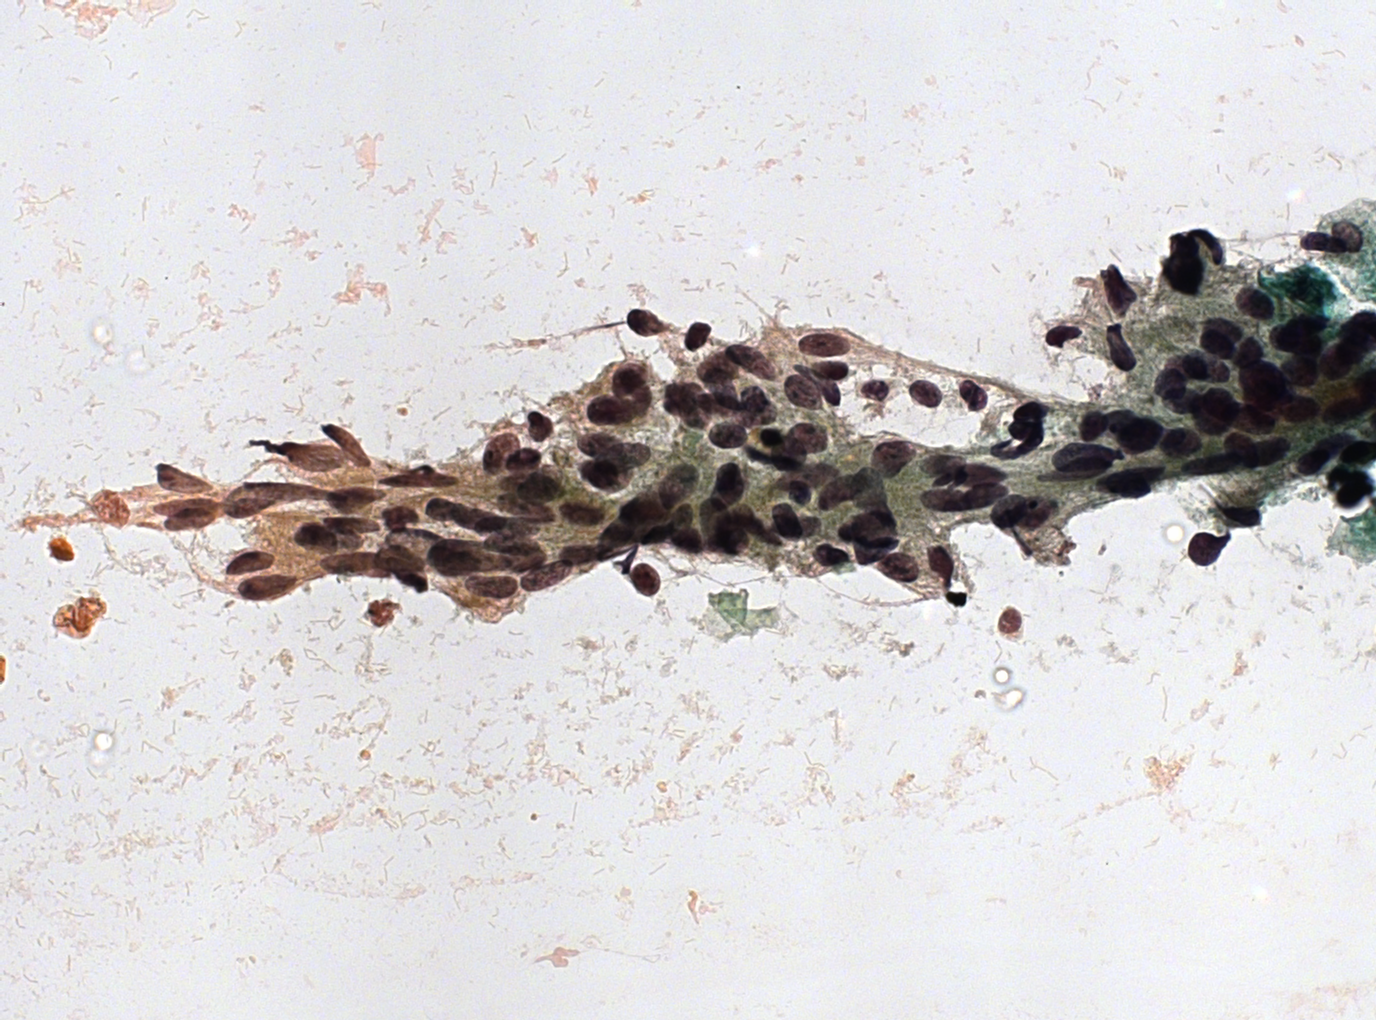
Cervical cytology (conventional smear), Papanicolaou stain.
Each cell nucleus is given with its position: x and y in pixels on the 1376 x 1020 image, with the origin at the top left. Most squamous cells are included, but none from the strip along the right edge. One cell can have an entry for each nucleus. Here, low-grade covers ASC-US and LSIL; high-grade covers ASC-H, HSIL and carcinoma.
- x=1116, y=286: high-grade
- x=641, y=317: high-grade
- x=1061, y=334: high-grade
- x=828, y=346: high-grade
- x=1218, y=349: high-grade
- x=1121, y=355: high-grade
- x=720, y=356: high-grade
- x=759, y=364: high-grade
- x=1197, y=370: high-grade
- x=825, y=374: high-grade
- x=627, y=383: high-grade
- x=825, y=383: high-grade
- x=971, y=390: high-grade
- x=731, y=394: high-grade
- x=806, y=394: high-grade
- x=932, y=398: high-grade
- x=753, y=406: high-grade
- x=692, y=415: high-grade
- x=1209, y=418: high-grade
- x=1142, y=430: high-grade
- x=605, y=442: high-grade
- x=732, y=442: high-grade
- x=504, y=443: high-grade
- x=1181, y=443: high-grade
- x=348, y=446: high-grade
- x=629, y=452: high-grade
- x=1074, y=455: high-grade
- x=321, y=457: high-grade
- x=891, y=458: high-grade
- x=1205, y=466: high-grade
- x=608, y=467: high-grade
- x=981, y=475: high-grade
- x=416, y=476: high-grade
- x=681, y=478: high-grade
- x=186, y=481: high-grade
- x=725, y=485: high-grade
- x=1128, y=485: high-grade
- x=533, y=487: high-grade
- x=842, y=487: high-grade
- x=947, y=496: high-grade
- x=984, y=496: high-grade
- x=356, y=499: high-grade
- x=528, y=502: high-grade
- x=249, y=506: high-grade
- x=441, y=506: high-grade
- x=194, y=508: high-grade
- x=707, y=512: high-grade
- x=482, y=518: high-grade
- x=195, y=520: high-grade
- x=752, y=524: high-grade
- x=512, y=526: high-grade
- x=737, y=527: high-grade
- x=360, y=529: high-grade
- x=618, y=532: high-grade
- x=329, y=535: high-grade
- x=413, y=544: high-grade
- x=1211, y=547: high-grade
- x=828, y=548: high-grade
- x=873, y=551: high-grade
- x=518, y=553: high-grade
- x=582, y=553: high-grade
- x=450, y=554: high-grade
- x=945, y=556: high-grade
- x=254, y=557: high-grade
- x=407, y=557: high-grade
- x=350, y=560: high-grade
- x=900, y=572: high-grade
- x=546, y=575: high-grade
- x=645, y=578: high-grade
- x=270, y=587: high-grade
- x=498, y=589: high-grade
Highest grade among these cells: high-grade (ASC-H or worse).